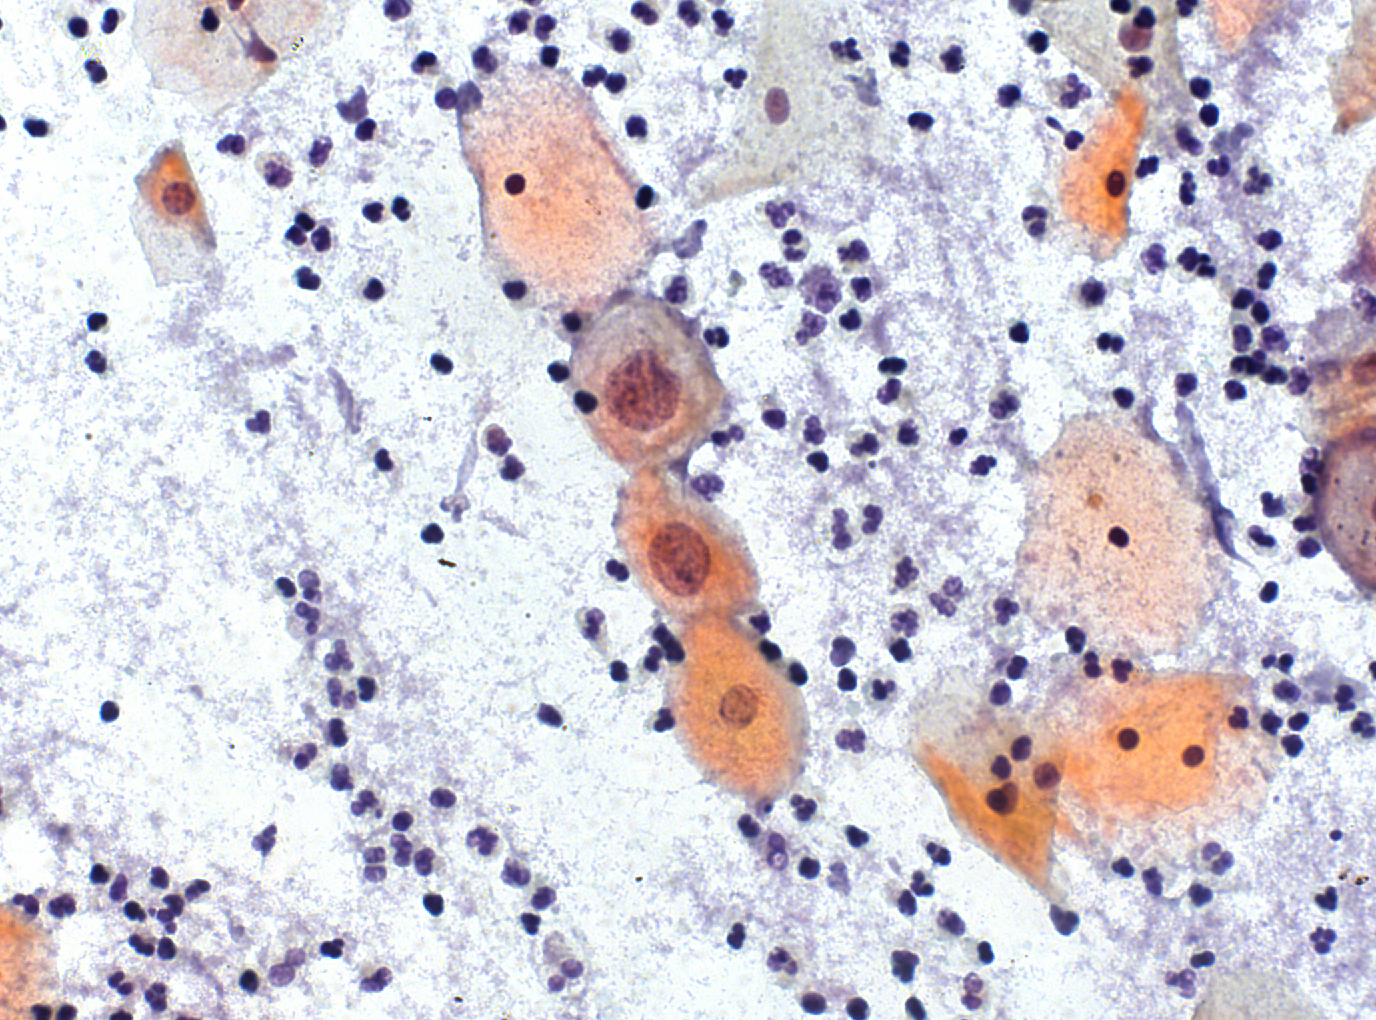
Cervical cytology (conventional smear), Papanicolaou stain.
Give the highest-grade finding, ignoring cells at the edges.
Low-grade (ASC-US or LSIL).
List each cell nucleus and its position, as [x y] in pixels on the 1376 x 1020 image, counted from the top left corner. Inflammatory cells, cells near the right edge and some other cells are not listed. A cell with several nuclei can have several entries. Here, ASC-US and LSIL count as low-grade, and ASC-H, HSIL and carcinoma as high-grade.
NILM at [214 18]
NILM at [1139 42]
NILM at [784 110]
NILM at [1114 179]
NILM at [513 182]
NILM at [182 194]
Low-grade at [634 390]
NILM at [1120 541]
Low-grade at [682 562]
Low-grade at [739 705]
NILM at [1127 745]
NILM at [1190 760]
NILM at [1050 776]
NILM at [1014 796]